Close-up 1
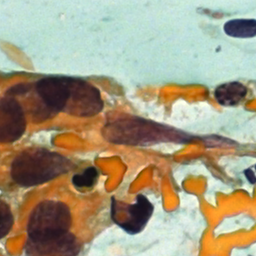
Cervical cytology (conventional smear), Papanicolaou stain.
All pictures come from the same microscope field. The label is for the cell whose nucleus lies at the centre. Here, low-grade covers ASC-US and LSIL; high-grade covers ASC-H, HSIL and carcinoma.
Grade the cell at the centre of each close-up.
Read as high-grade.
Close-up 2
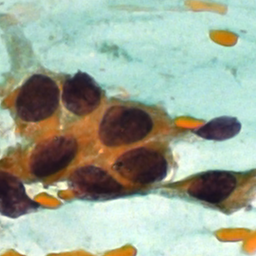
Seen here: high-grade.
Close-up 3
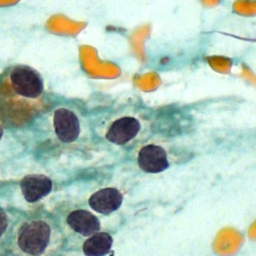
Read as NILM.
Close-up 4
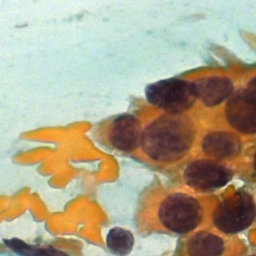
Interpretation: high-grade.
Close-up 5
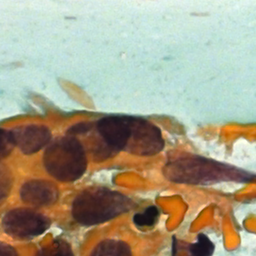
Classified as high-grade.
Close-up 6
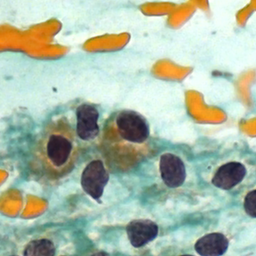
Interpretation: high-grade.
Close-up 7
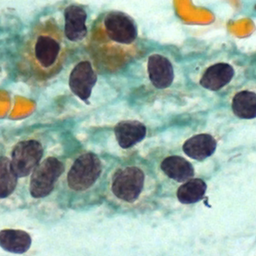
Interpretation: NILM.
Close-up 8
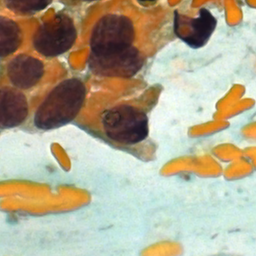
Read as high-grade.